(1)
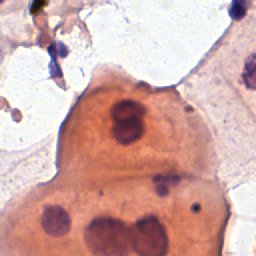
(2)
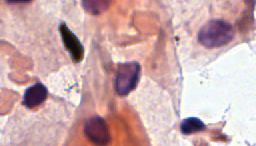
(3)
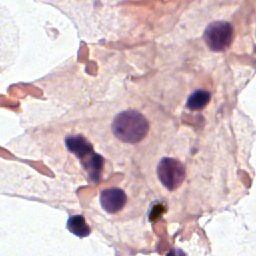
Pap test, conventional preparation, light microscopy.
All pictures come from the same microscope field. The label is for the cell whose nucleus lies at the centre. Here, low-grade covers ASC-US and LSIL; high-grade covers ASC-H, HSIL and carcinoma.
Image 1: negative (NILM)
Image 2: negative (NILM)
Image 3: negative (NILM)